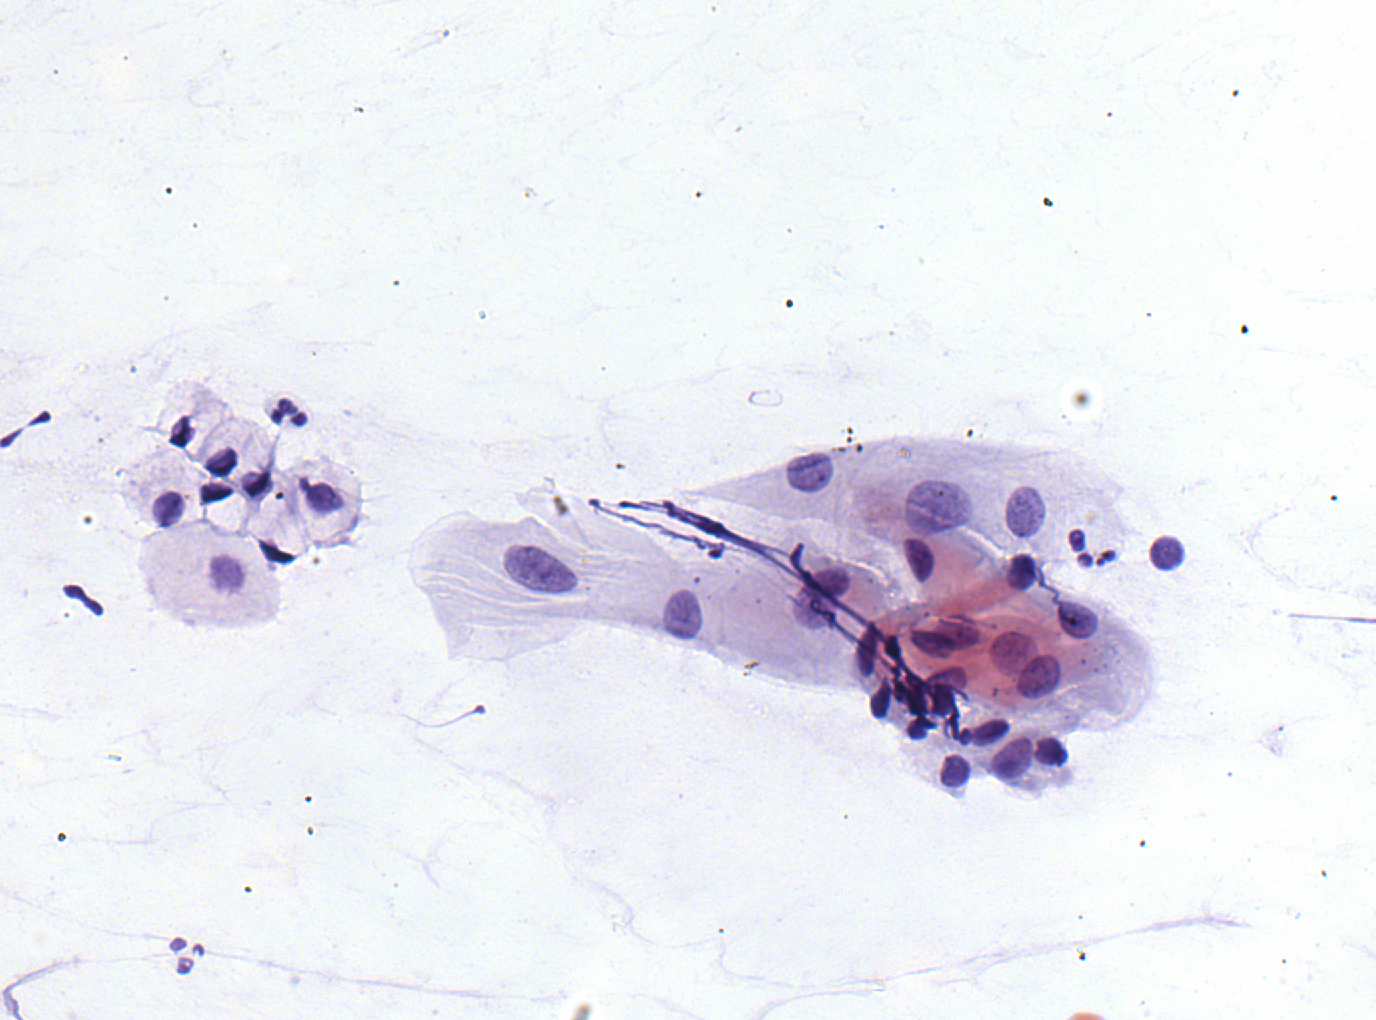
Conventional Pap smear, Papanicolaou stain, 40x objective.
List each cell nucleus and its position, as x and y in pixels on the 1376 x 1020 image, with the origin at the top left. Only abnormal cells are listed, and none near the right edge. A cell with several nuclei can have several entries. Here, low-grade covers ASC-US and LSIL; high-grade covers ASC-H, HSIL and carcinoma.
Atypical or low-grade squamous change (ASC-US or LSIL): x=927, y=507; x=534, y=568
Most severe finding listed: atypical or low-grade squamous change (ASC-US or LSIL).